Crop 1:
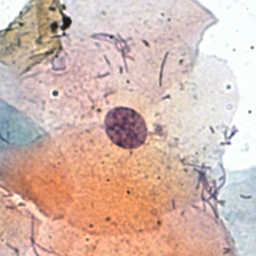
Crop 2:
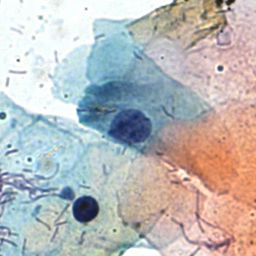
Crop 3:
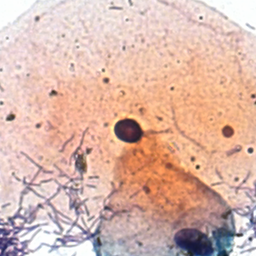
Cervical cytology (conventional smear), Papanicolaou stain.
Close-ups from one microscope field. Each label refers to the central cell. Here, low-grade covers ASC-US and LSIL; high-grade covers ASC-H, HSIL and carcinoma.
Crop 1: negative for intraepithelial lesion or malignancy (NILM)
Crop 2: negative for intraepithelial lesion or malignancy (NILM)
Crop 3: negative for intraepithelial lesion or malignancy (NILM)